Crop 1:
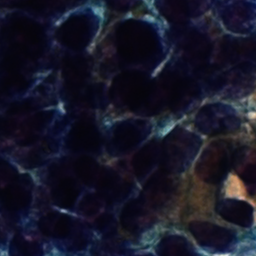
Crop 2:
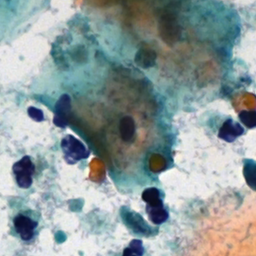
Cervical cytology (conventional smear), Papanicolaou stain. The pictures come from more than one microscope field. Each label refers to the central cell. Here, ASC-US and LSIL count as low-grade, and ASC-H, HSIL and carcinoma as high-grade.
Crop 1: high-grade (ASC-H or worse)
Crop 2: negative for intraepithelial lesion or malignancy (NILM)